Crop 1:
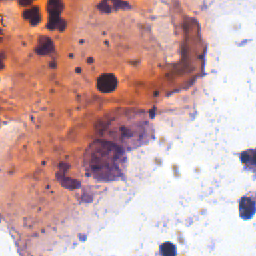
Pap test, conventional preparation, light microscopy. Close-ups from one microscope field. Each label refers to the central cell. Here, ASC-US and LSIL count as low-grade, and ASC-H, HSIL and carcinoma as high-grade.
Grade: low-grade (ASC-US or LSIL)
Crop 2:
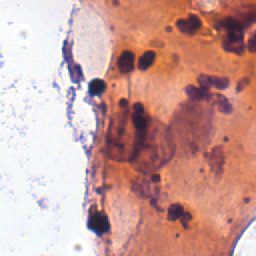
Grade: low-grade (ASC-US or LSIL)
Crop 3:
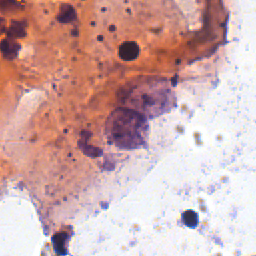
Grade: low-grade (ASC-US or LSIL)
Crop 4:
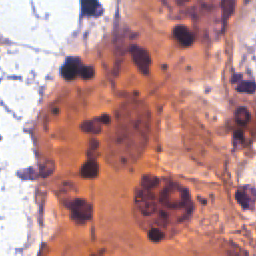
Grade: low-grade (ASC-US or LSIL)
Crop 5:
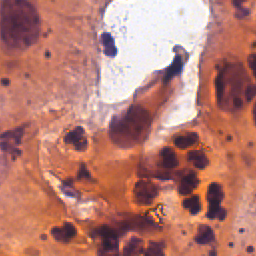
Grade: low-grade (ASC-US or LSIL)
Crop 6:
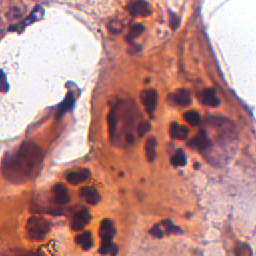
Grade: low-grade (ASC-US or LSIL)
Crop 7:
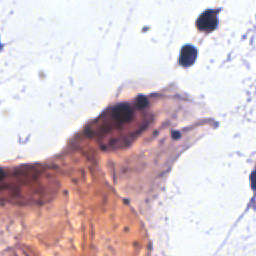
Grade: low-grade (ASC-US or LSIL)
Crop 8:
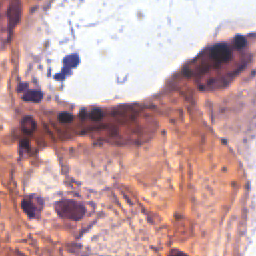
Grade: low-grade (ASC-US or LSIL)